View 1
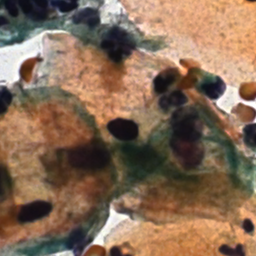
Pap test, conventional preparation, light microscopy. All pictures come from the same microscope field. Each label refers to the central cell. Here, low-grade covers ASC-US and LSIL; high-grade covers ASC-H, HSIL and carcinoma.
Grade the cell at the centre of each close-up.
Read as negative for intraepithelial lesion or malignancy (NILM).
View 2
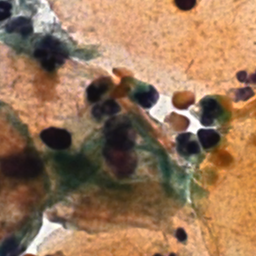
Read as negative for intraepithelial lesion or malignancy (NILM).
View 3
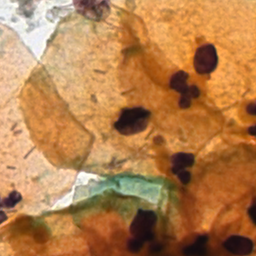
Classified as negative for intraepithelial lesion or malignancy (NILM).
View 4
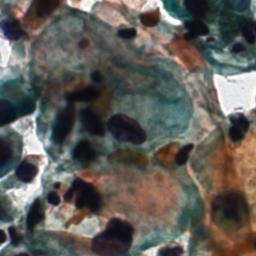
Seen here: negative for intraepithelial lesion or malignancy (NILM).
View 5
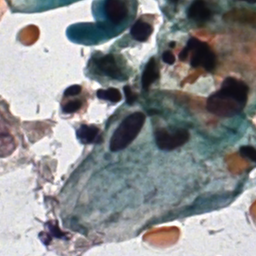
Negative for intraepithelial lesion or malignancy (NILM).